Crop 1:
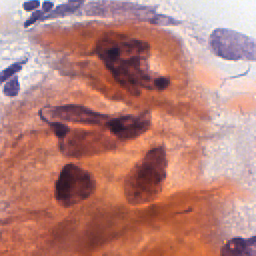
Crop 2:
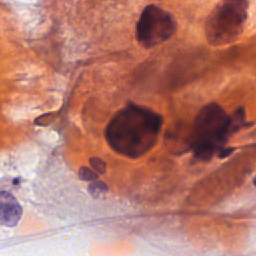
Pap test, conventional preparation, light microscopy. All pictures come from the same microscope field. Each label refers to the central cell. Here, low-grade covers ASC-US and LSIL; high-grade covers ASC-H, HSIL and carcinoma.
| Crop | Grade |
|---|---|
| 1 | low-grade range, ASC-US to LSIL |
| 2 | low-grade range, ASC-US to LSIL |